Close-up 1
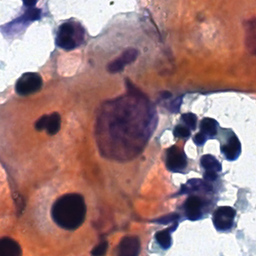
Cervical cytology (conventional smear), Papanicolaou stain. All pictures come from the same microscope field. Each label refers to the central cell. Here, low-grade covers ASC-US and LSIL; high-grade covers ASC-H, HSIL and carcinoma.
Grade: low-grade
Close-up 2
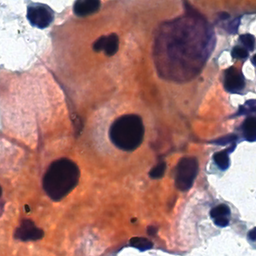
Grade: low-grade
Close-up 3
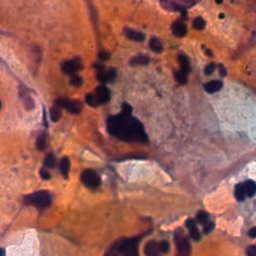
Grade: low-grade
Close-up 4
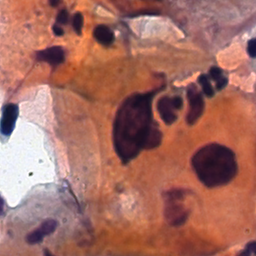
Grade: low-grade
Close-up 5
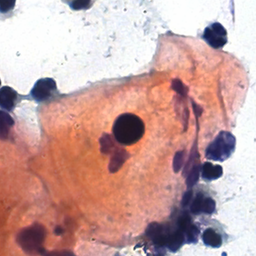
Grade: low-grade